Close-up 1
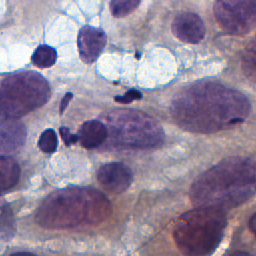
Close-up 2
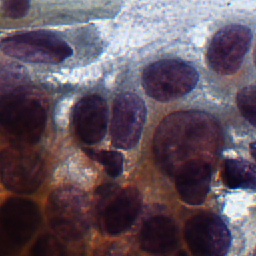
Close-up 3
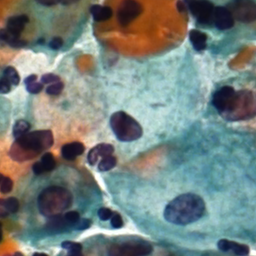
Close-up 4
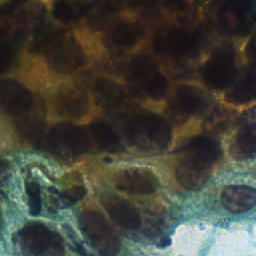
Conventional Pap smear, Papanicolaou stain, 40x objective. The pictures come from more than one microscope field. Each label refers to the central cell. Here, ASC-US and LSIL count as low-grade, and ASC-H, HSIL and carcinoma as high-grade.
Close-up 1: high-grade
Close-up 2: high-grade
Close-up 3: negative (NILM)
Close-up 4: high-grade